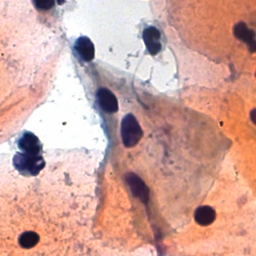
Pap test, conventional preparation, light microscopy.
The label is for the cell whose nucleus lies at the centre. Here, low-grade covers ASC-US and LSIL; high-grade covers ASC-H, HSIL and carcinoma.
Negative for intraepithelial lesion or malignancy (NILM).